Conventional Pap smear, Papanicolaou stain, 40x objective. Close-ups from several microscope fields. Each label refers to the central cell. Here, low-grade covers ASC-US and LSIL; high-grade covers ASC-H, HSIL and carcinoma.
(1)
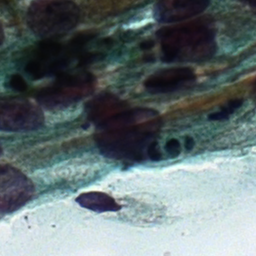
{"grade": "high-grade"}
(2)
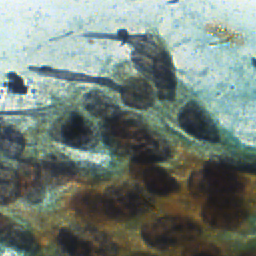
{"grade": "high-grade"}
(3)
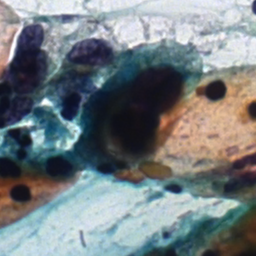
{"grade": "high-grade"}
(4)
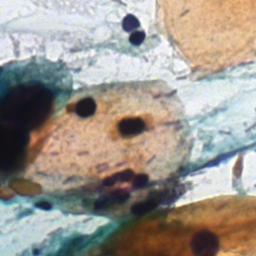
{"grade": "NILM"}
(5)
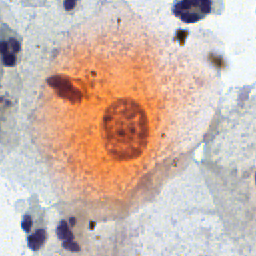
{"grade": "low-grade"}